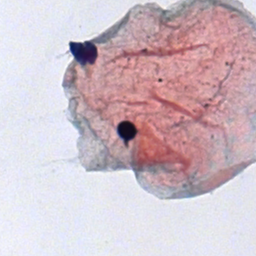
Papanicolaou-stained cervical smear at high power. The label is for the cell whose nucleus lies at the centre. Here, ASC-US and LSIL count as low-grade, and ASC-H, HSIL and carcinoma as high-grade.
Classified as NILM.